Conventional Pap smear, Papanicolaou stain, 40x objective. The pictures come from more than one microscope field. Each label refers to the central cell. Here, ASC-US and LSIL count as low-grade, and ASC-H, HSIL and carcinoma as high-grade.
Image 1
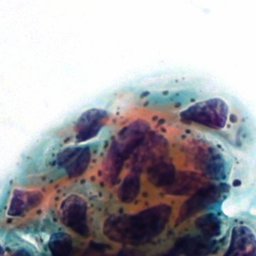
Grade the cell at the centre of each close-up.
Classified as high-grade range, ASC-H to squamous cell carcinoma.
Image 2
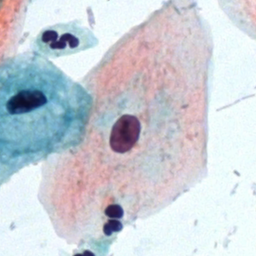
NILM.
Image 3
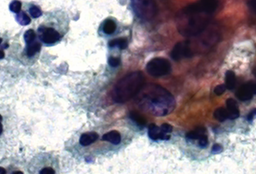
Read as high-grade range, ASC-H to squamous cell carcinoma.
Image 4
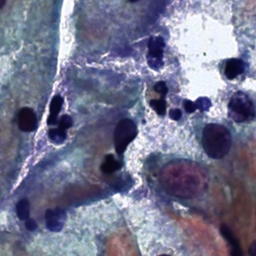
Interpretation: NILM.
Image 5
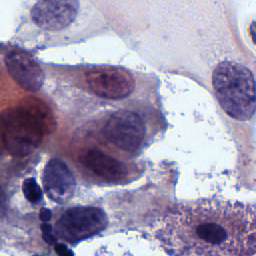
Seen here: high-grade range, ASC-H to squamous cell carcinoma.
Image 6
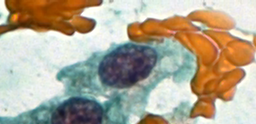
Seen here: high-grade range, ASC-H to squamous cell carcinoma.
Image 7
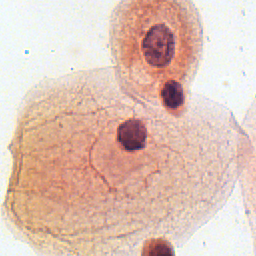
Seen here: NILM.
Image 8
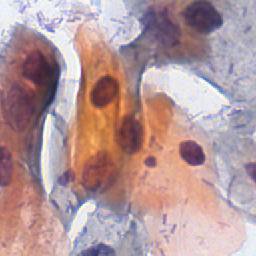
Seen here: NILM.